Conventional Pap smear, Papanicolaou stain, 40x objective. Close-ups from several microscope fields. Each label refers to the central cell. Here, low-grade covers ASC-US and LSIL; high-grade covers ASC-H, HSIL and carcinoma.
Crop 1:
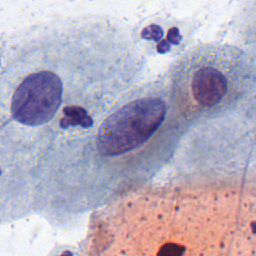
{"grade": "low-grade"}
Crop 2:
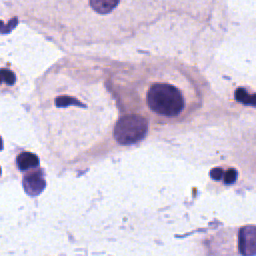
{"grade": "NILM"}
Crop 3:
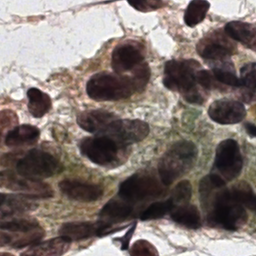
{"grade": "high-grade"}
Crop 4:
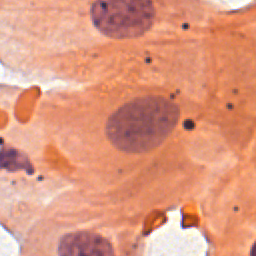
{"grade": "low-grade"}
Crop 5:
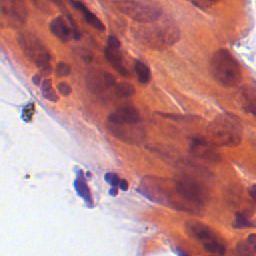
{"grade": "low-grade"}
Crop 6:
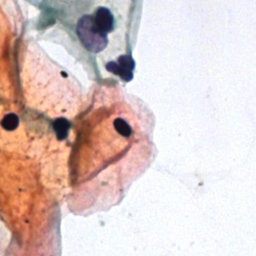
{"grade": "NILM"}
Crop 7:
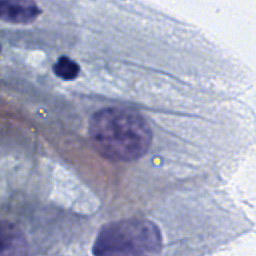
{"grade": "low-grade"}
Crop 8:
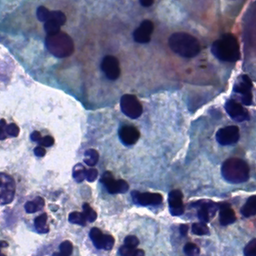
{"grade": "NILM"}